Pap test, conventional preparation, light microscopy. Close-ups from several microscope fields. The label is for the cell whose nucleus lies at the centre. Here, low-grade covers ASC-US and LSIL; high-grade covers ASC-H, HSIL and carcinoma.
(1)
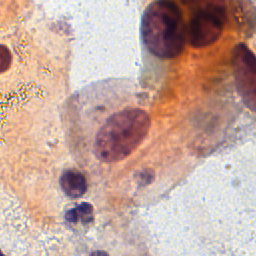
Interpretation: atypical or low-grade squamous change (ASC-US or LSIL).
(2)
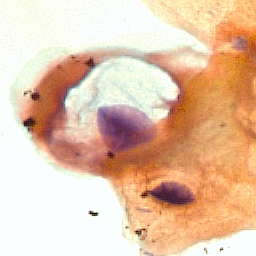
Interpretation: atypical or low-grade squamous change (ASC-US or LSIL).
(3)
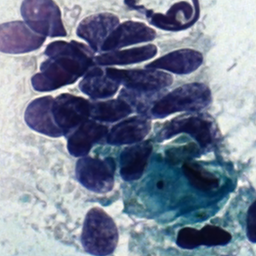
Interpretation: high-grade range, ASC-H to squamous cell carcinoma.
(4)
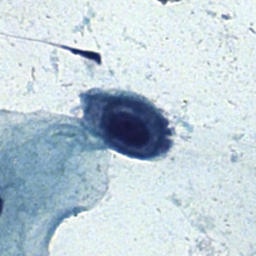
Atypical or low-grade squamous change (ASC-US or LSIL).
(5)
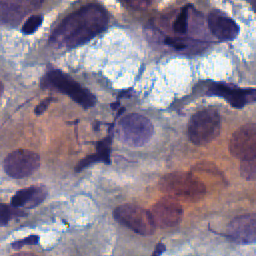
Classified as negative for intraepithelial lesion or malignancy (NILM).